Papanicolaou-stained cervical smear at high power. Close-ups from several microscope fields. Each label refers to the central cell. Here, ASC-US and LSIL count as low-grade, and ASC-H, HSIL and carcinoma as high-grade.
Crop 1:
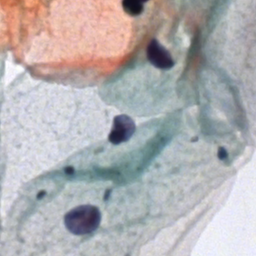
Grade: negative for intraepithelial lesion or malignancy (NILM)
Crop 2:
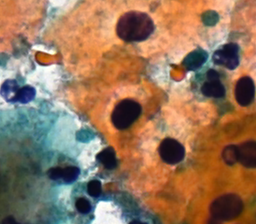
Grade: low-grade (ASC-US or LSIL)
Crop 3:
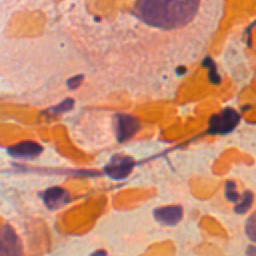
Grade: negative for intraepithelial lesion or malignancy (NILM)
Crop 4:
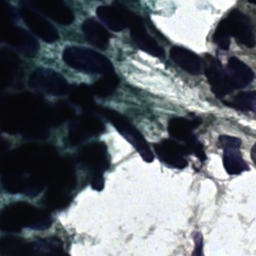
Grade: high-grade